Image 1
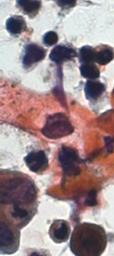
Conventional Pap smear, Papanicolaou stain, 40x objective.
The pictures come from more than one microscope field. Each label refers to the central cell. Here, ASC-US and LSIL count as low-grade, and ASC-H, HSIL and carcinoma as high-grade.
Classified as low-grade (ASC-US or LSIL).
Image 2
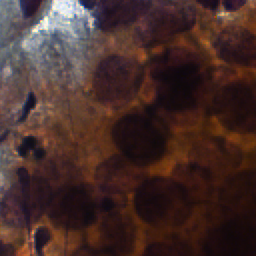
Seen here: high-grade squamous abnormality (ASC-H, HSIL or carcinoma).
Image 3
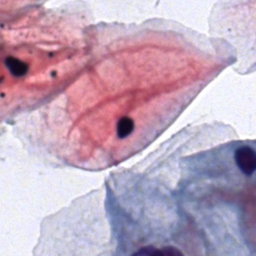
Classified as NILM.
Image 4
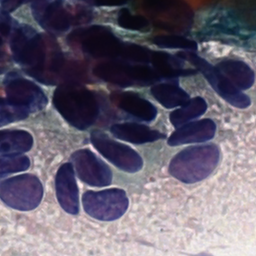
Interpretation: high-grade squamous abnormality (ASC-H, HSIL or carcinoma).
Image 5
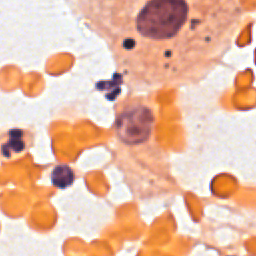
Seen here: NILM.
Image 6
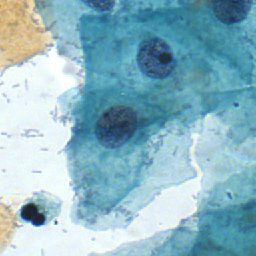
Classified as NILM.